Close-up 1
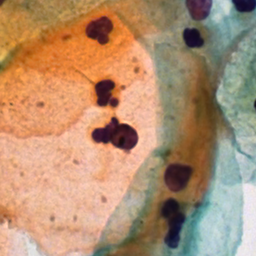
Papanicolaou-stained cervical smear at high power.
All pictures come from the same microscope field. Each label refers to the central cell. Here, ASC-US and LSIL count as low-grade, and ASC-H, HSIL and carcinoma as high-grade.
Interpretation: NILM.
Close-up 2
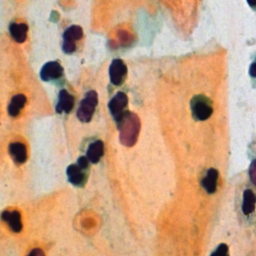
Interpretation: NILM.
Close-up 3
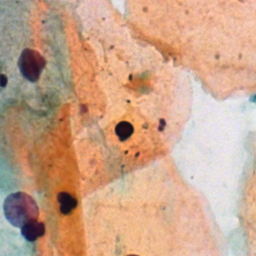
Read as NILM.
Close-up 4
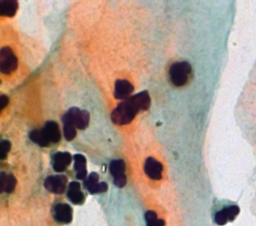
Read as NILM.
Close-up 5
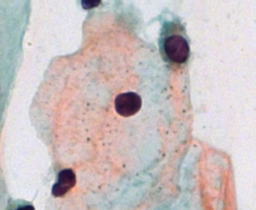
Interpretation: NILM.
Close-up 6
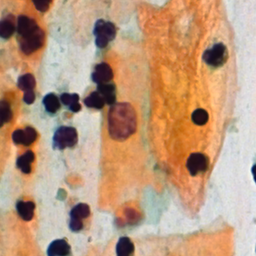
NILM.